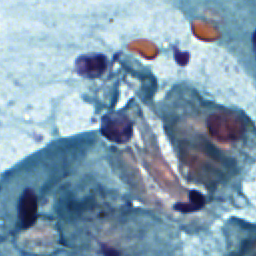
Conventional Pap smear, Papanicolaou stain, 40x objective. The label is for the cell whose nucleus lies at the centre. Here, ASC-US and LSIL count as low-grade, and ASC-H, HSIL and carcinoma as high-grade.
Grade: NILM